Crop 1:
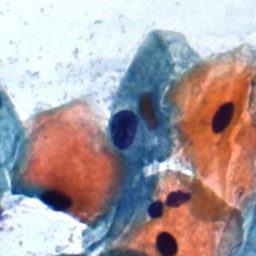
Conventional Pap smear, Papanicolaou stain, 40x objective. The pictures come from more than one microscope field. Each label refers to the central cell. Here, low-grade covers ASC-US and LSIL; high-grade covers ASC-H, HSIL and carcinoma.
{"grade": "NILM"}
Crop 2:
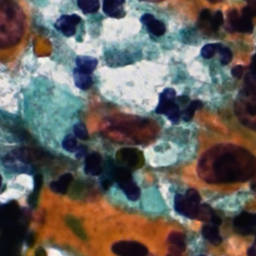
{"grade": "high-grade"}
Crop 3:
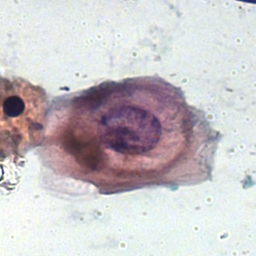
{"grade": "low-grade"}
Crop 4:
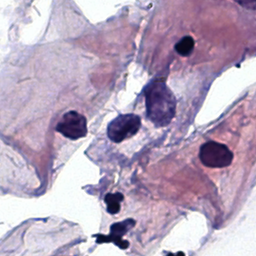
{"grade": "NILM"}
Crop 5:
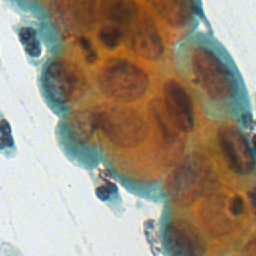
{"grade": "NILM"}
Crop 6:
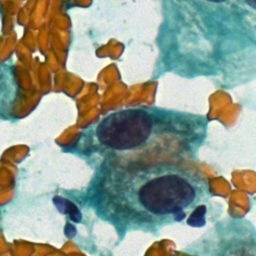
{"grade": "high-grade"}
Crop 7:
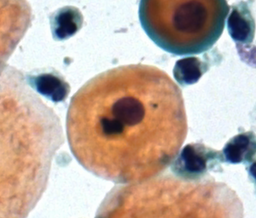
{"grade": "NILM"}
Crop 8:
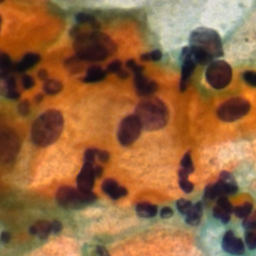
{"grade": "NILM"}